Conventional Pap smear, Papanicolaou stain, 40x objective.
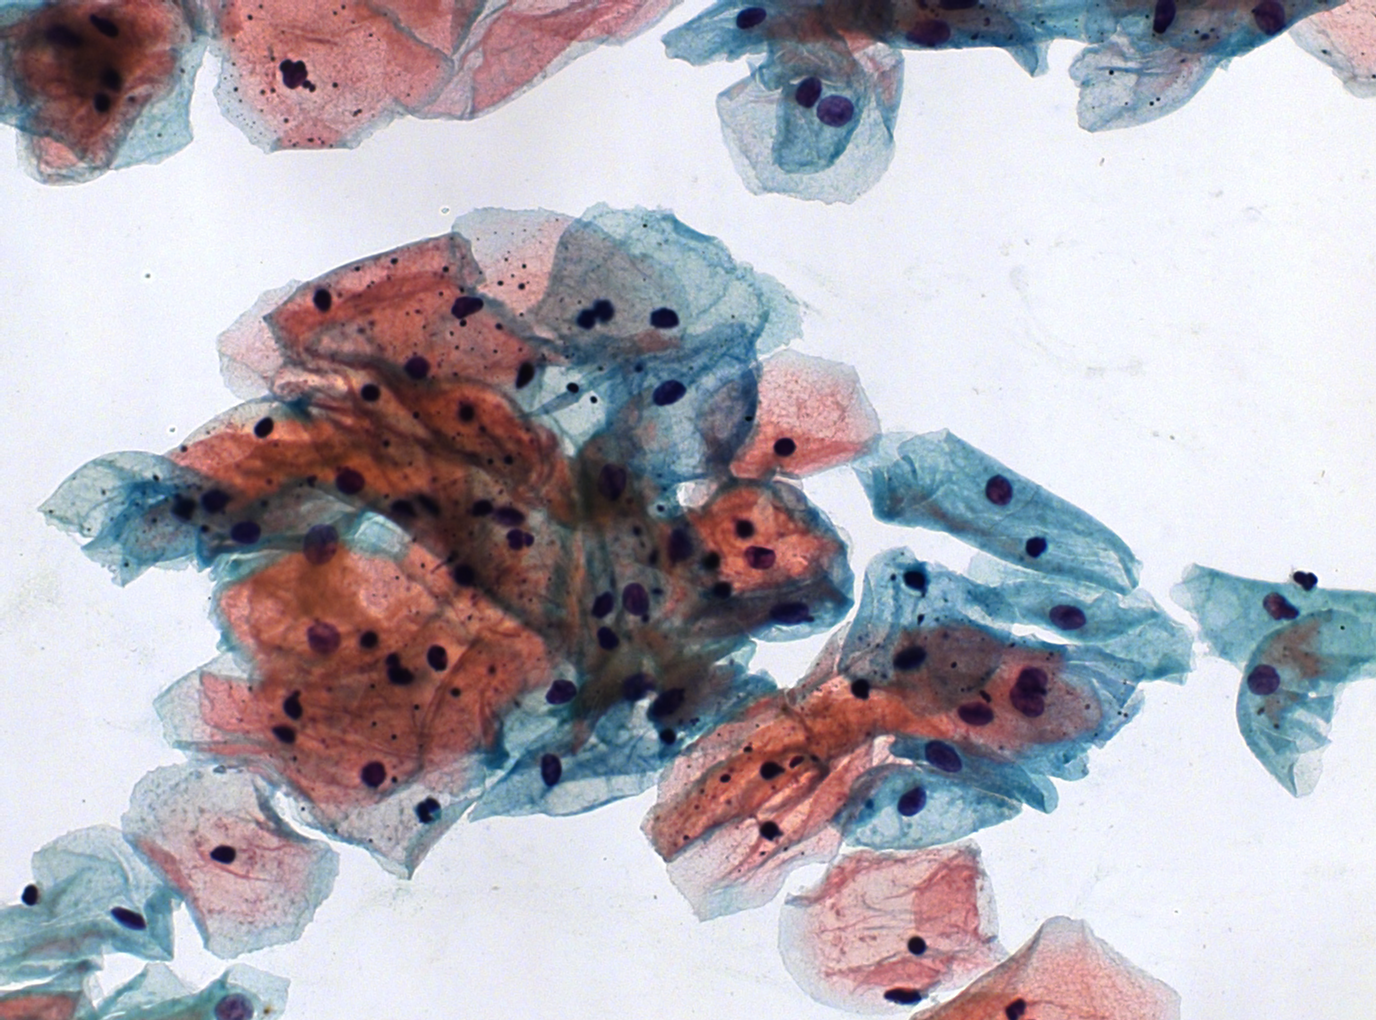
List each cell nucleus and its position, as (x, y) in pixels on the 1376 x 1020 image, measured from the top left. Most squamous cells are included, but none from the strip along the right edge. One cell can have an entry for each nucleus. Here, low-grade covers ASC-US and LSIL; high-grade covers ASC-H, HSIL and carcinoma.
Negative (NILM): (749, 13); (930, 28); (290, 73); (809, 92); (102, 98); (849, 105); (317, 291); (465, 309); (594, 316); (680, 320); (417, 362); (527, 362); (674, 385); (364, 400); (268, 420); (785, 448); (349, 469); (614, 482); (212, 488); (998, 490); (497, 518); (250, 525); (745, 530); (317, 537); (1040, 544); (680, 549); (764, 559); (922, 585); (1278, 602); (632, 603); (779, 609); (1068, 617); (334, 634); (604, 642); (439, 653); (912, 657); (399, 674); (1266, 676); (1033, 679); (632, 682); (563, 690); (668, 690); (863, 691); (1025, 701); (297, 704); (979, 709); (289, 727); (944, 752); (769, 762); (377, 766); (555, 766); (908, 799); (775, 824); (223, 850); (124, 916); (915, 945); (906, 994); (236, 1008)
Highest grade among these cells: negative (NILM).